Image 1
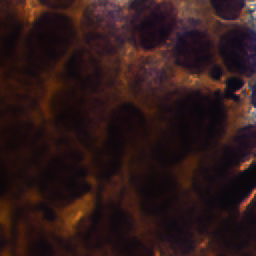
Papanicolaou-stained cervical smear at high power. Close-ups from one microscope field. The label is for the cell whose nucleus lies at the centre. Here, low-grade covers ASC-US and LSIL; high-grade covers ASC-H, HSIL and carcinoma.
Grade: high-grade
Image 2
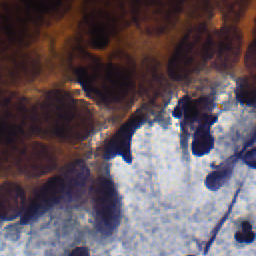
Grade: high-grade
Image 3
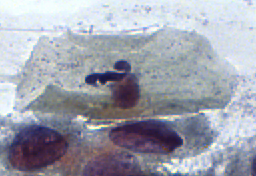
Grade: NILM
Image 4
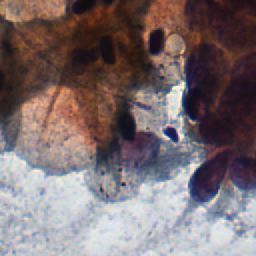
Grade: NILM
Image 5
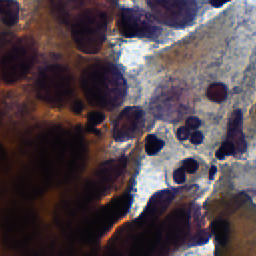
Grade: high-grade